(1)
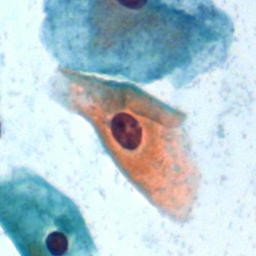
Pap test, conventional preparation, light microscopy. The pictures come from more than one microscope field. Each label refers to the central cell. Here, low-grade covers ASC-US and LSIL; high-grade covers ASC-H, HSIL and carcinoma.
Negative for intraepithelial lesion or malignancy (NILM).
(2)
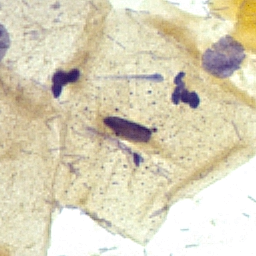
Interpretation: negative for intraepithelial lesion or malignancy (NILM).